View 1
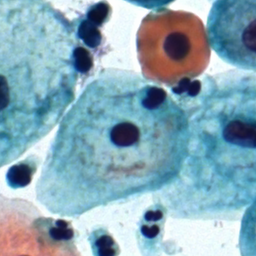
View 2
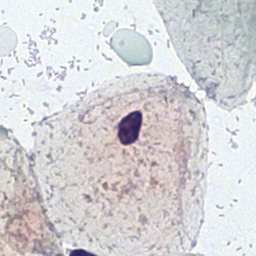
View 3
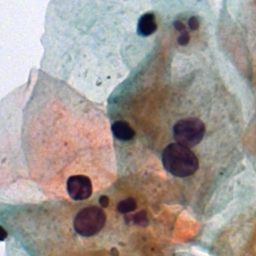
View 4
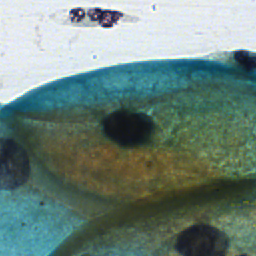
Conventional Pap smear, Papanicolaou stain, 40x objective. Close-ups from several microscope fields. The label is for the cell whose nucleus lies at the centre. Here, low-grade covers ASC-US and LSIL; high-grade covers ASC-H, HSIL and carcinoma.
View 1: negative for intraepithelial lesion or malignancy (NILM)
View 2: negative for intraepithelial lesion or malignancy (NILM)
View 3: negative for intraepithelial lesion or malignancy (NILM)
View 4: low-grade range, ASC-US to LSIL